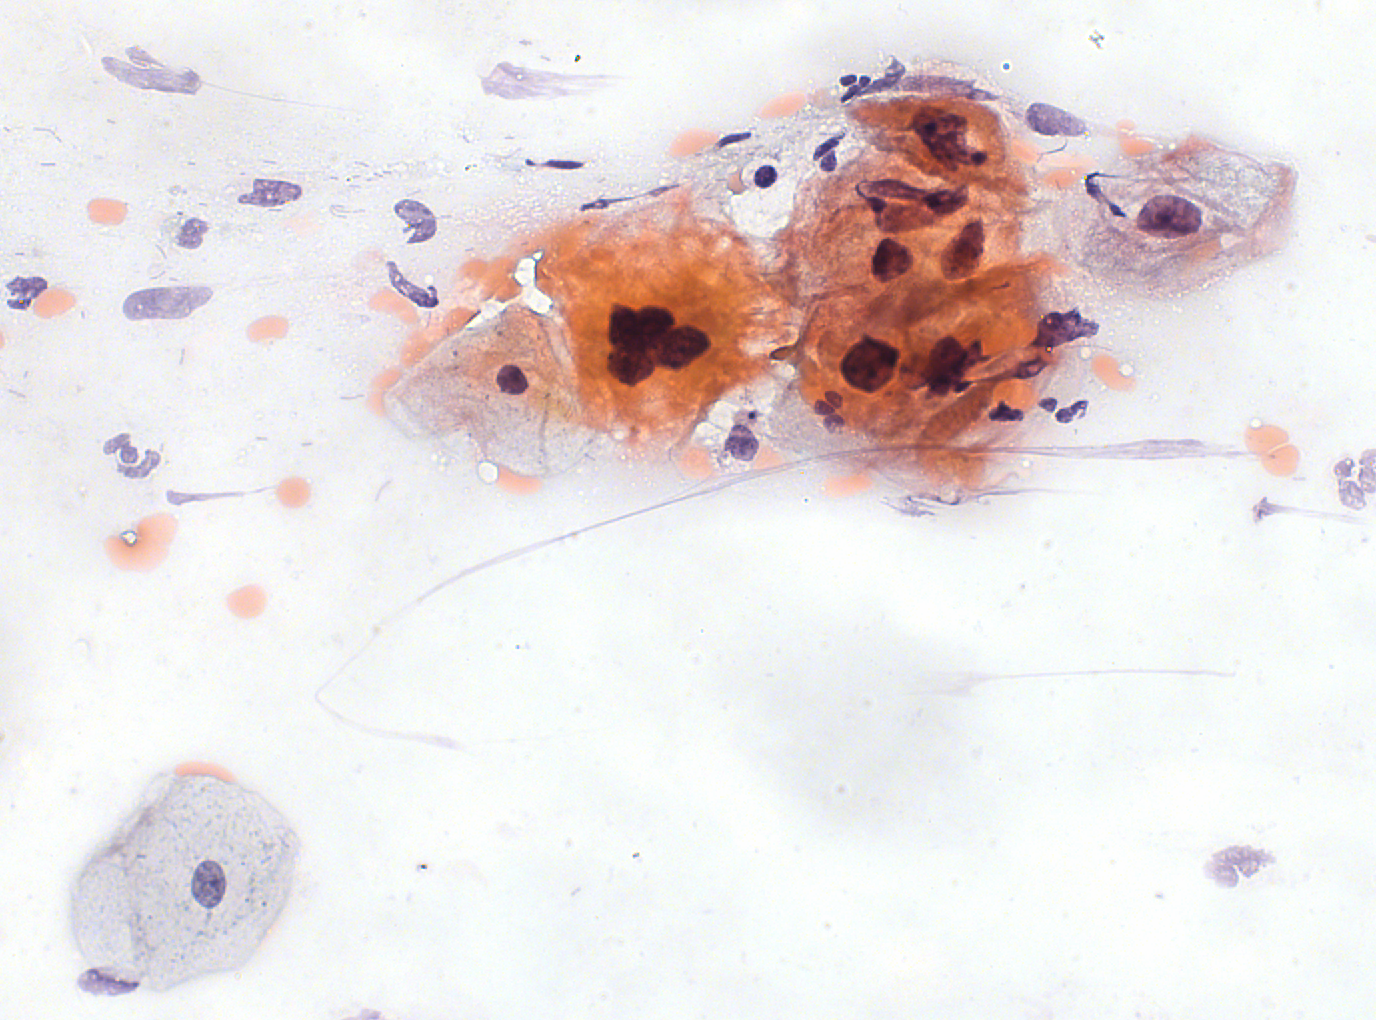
Pap test, conventional preparation, light microscopy.
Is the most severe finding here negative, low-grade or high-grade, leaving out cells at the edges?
Low-grade (ASC-US or LSIL).
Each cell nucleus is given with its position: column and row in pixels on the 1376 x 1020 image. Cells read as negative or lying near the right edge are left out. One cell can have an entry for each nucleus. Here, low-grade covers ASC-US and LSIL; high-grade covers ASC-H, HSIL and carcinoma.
Atypical or low-grade squamous change (ASC-US or LSIL): column 948, row 137; column 895, row 192; column 945, row 203; column 907, row 218; column 1163, row 218; column 965, row 250; column 892, row 260; column 662, row 324; column 685, row 348; column 630, row 362; column 864, row 362; column 952, row 362